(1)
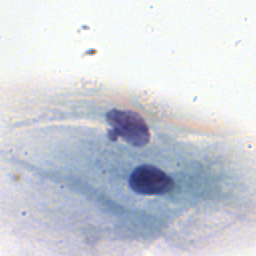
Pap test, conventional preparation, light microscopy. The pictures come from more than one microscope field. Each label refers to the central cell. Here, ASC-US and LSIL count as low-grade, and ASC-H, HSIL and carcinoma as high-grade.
Classified as NILM.
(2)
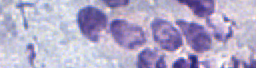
Classified as NILM.
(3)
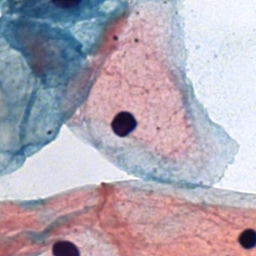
NILM.
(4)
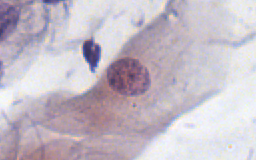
NILM.
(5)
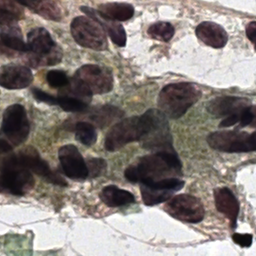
Interpretation: high-grade.